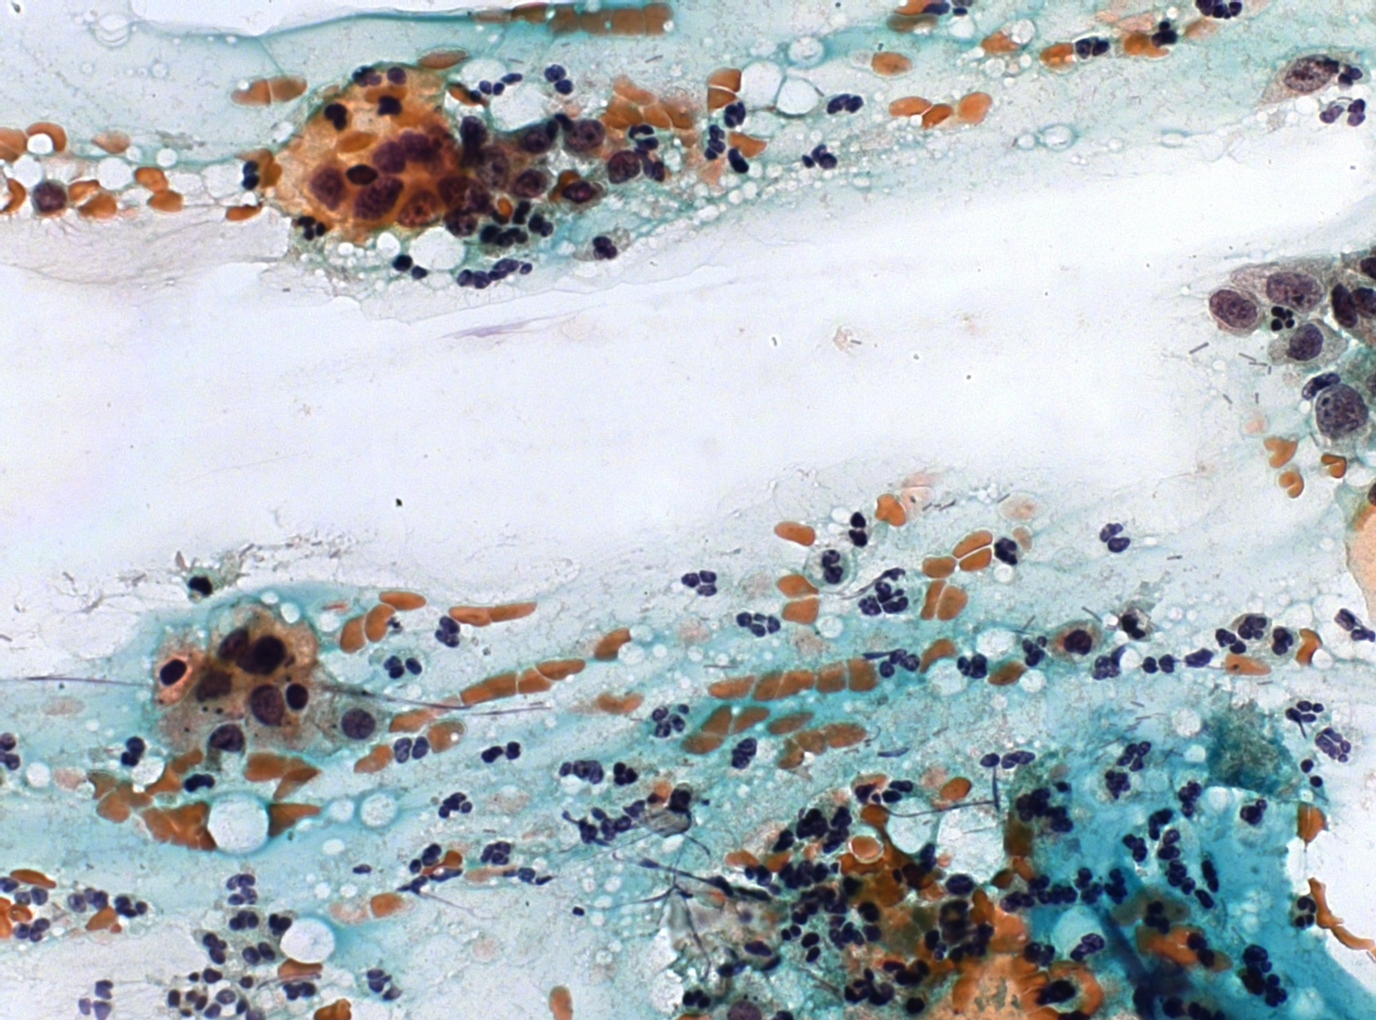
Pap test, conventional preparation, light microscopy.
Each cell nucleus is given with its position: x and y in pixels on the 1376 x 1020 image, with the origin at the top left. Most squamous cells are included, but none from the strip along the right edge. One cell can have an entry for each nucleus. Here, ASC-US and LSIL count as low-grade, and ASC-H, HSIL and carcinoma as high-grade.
1. High-grade: x=584, y=135
2. High-grade: x=537, y=137
3. High-grade: x=418, y=145
4. High-grade: x=394, y=152
5. High-grade: x=625, y=165
6. High-grade: x=494, y=166
7. High-grade: x=329, y=182
8. High-grade: x=530, y=182
9. High-grade: x=580, y=190
10. High-grade: x=464, y=191
11. High-grade: x=378, y=201
12. High-grade: x=418, y=210
13. High-grade: x=462, y=220
14. High-grade: x=1224, y=300
15. High-grade: x=1242, y=315
16. High-grade: x=234, y=643
17. High-grade: x=264, y=653
18. High-grade: x=213, y=683
19. High-grade: x=268, y=704
20. NILM: x=359, y=724
21. High-grade: x=230, y=735
Listed nuclei by grade: 20 high-grade and 1 NILM.
Most severe finding listed: high-grade (ASC-H or worse).